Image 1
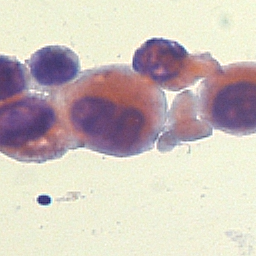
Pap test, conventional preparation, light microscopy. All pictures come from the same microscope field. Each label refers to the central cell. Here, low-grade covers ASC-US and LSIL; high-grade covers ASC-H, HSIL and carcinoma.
Grade: high-grade
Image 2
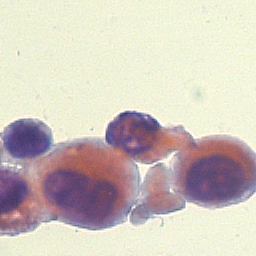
Grade: high-grade
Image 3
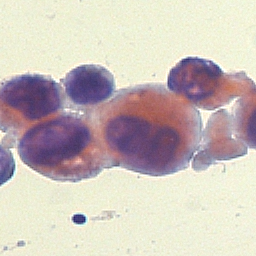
Grade: high-grade